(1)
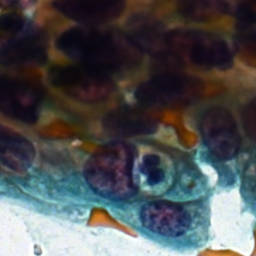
Papanicolaou-stained cervical smear at high power.
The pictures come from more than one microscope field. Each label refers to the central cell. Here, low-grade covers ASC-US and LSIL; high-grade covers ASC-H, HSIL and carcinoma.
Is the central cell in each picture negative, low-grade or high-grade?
Read as high-grade (ASC-H or worse).
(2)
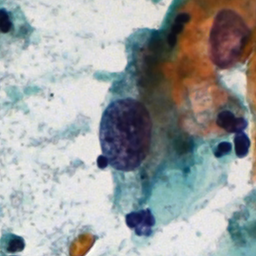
Atypical or low-grade squamous change (ASC-US or LSIL).
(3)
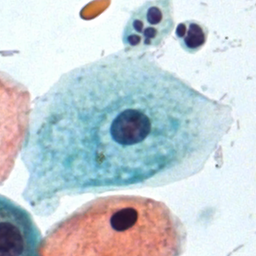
Seen here: NILM.